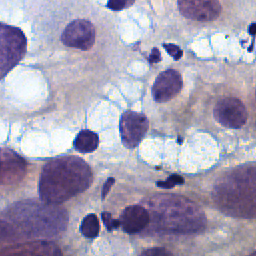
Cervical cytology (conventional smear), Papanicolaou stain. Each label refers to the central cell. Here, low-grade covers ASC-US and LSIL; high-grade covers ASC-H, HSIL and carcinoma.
NILM.